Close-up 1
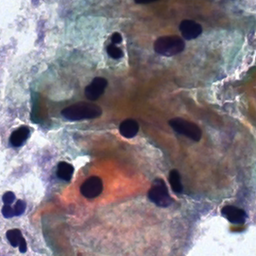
Papanicolaou-stained cervical smear at high power.
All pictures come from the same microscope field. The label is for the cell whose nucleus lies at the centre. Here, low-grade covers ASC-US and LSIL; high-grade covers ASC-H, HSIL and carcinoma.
Read as negative (NILM).
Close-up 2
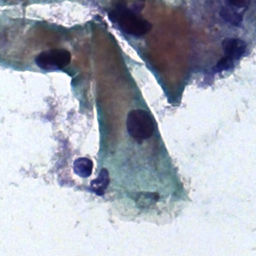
Interpretation: negative (NILM).
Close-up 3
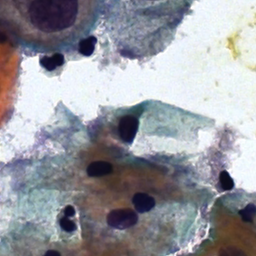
Classified as negative (NILM).
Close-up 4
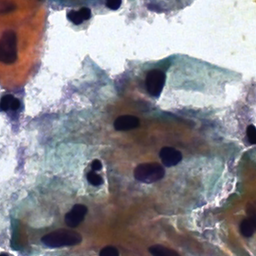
Seen here: negative (NILM).
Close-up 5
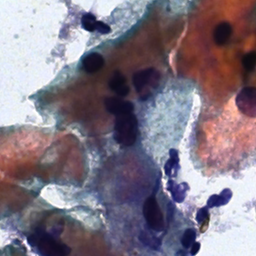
Seen here: negative (NILM).